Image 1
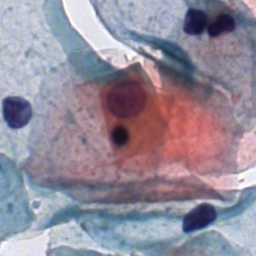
Cervical cytology (conventional smear), Papanicolaou stain.
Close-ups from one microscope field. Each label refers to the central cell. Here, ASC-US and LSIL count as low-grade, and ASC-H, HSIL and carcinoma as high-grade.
Grade: negative (NILM)
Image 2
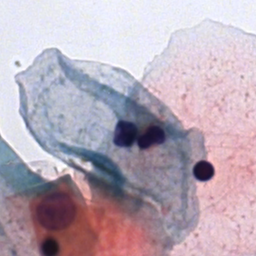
Grade: negative (NILM)